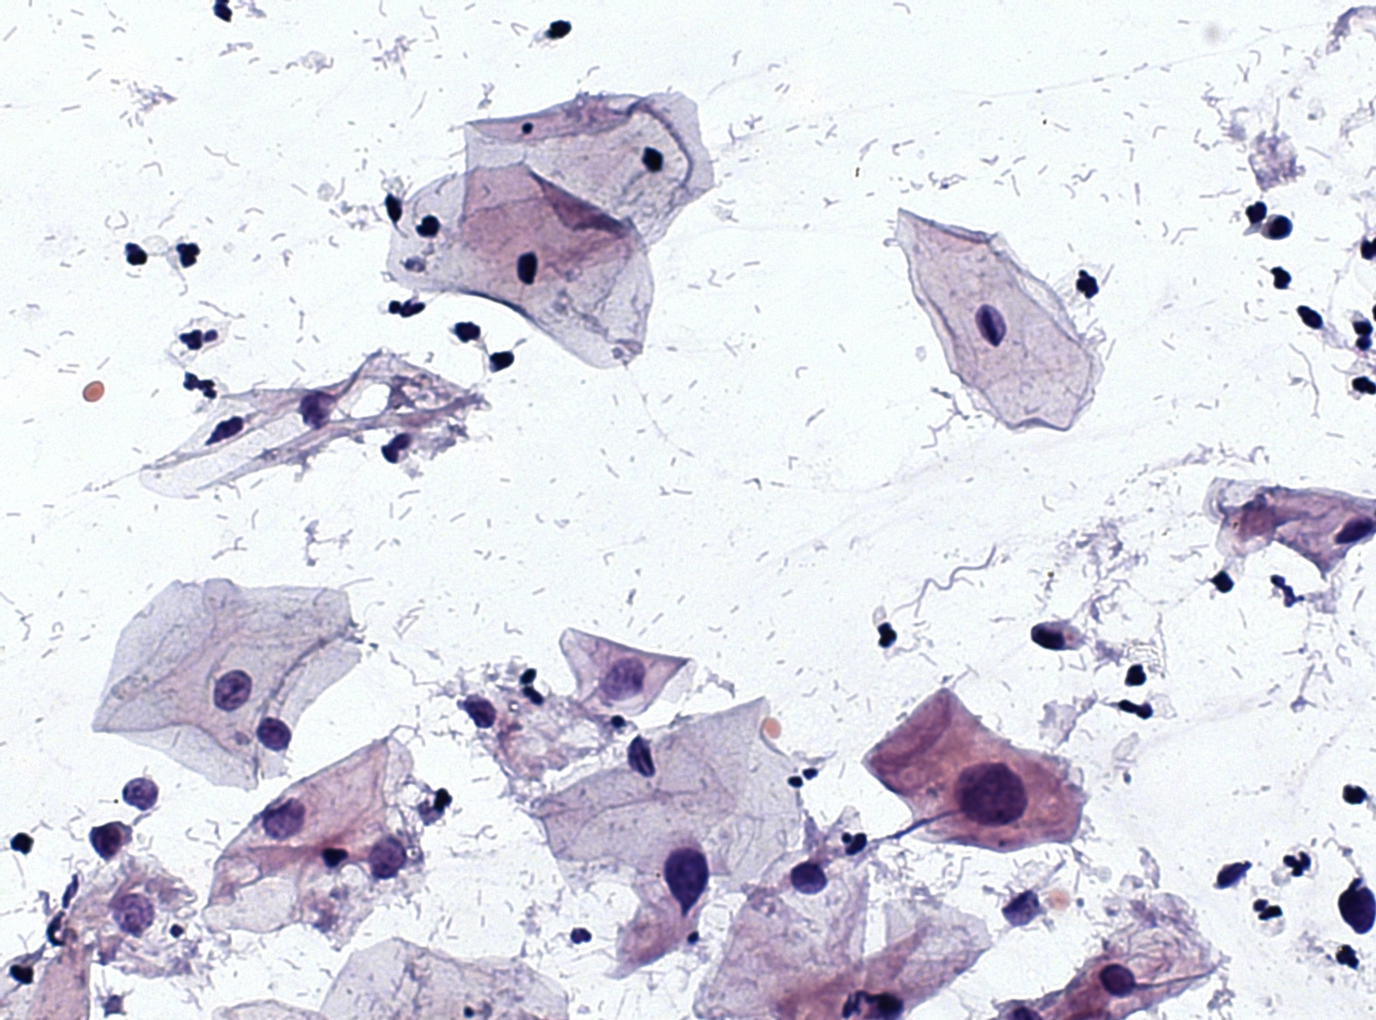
Conventional Pap smear, Papanicolaou stain, 40x objective.
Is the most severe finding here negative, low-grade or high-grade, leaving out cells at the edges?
Atypical or low-grade squamous change (ASC-US or LSIL).
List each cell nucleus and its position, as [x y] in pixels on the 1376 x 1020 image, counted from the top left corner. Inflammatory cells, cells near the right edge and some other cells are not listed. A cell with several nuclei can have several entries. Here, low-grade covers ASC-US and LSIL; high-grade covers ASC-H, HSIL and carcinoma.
Low-grade: [993 792]; [690 875]
Negative for intraepithelial lesion or malignancy (NILM): [657 158]; [532 268]; [988 320]; [629 671]; [228 686]; [274 724]; [640 760]; [298 815]; [390 855]; [813 876]; [139 912]; [1115 978]
Listed nuclei by grade: 12 NILM and 2 low-grade.